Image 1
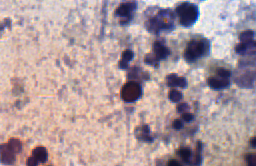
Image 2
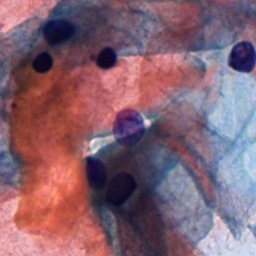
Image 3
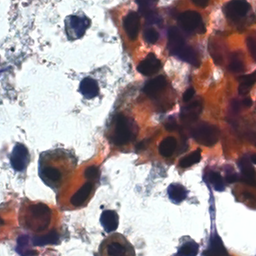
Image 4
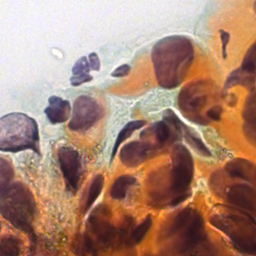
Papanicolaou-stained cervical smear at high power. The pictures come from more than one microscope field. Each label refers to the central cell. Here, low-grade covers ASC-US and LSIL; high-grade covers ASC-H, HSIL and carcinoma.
Image 1: NILM
Image 2: NILM
Image 3: high-grade
Image 4: high-grade